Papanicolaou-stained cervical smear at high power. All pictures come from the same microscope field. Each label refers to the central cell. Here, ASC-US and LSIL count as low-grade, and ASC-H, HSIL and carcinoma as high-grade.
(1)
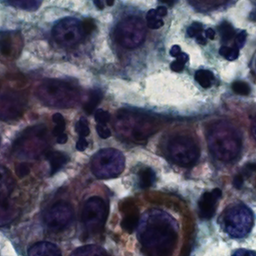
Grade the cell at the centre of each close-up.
Classified as high-grade.
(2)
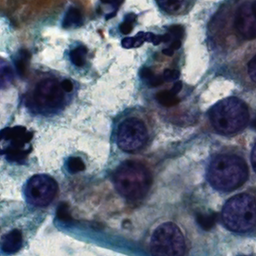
Interpretation: high-grade.
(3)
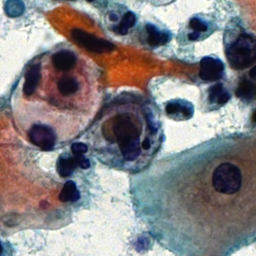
High-grade.
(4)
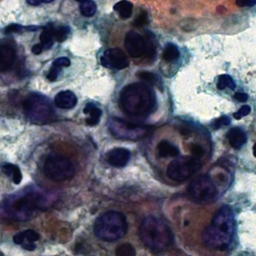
High-grade.
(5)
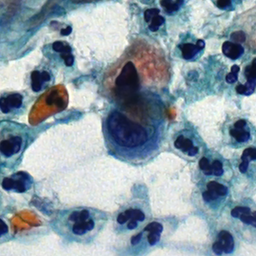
Classified as high-grade.
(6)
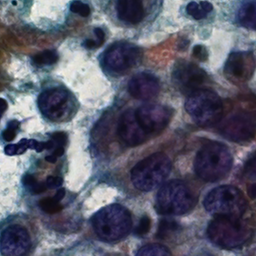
Read as high-grade.